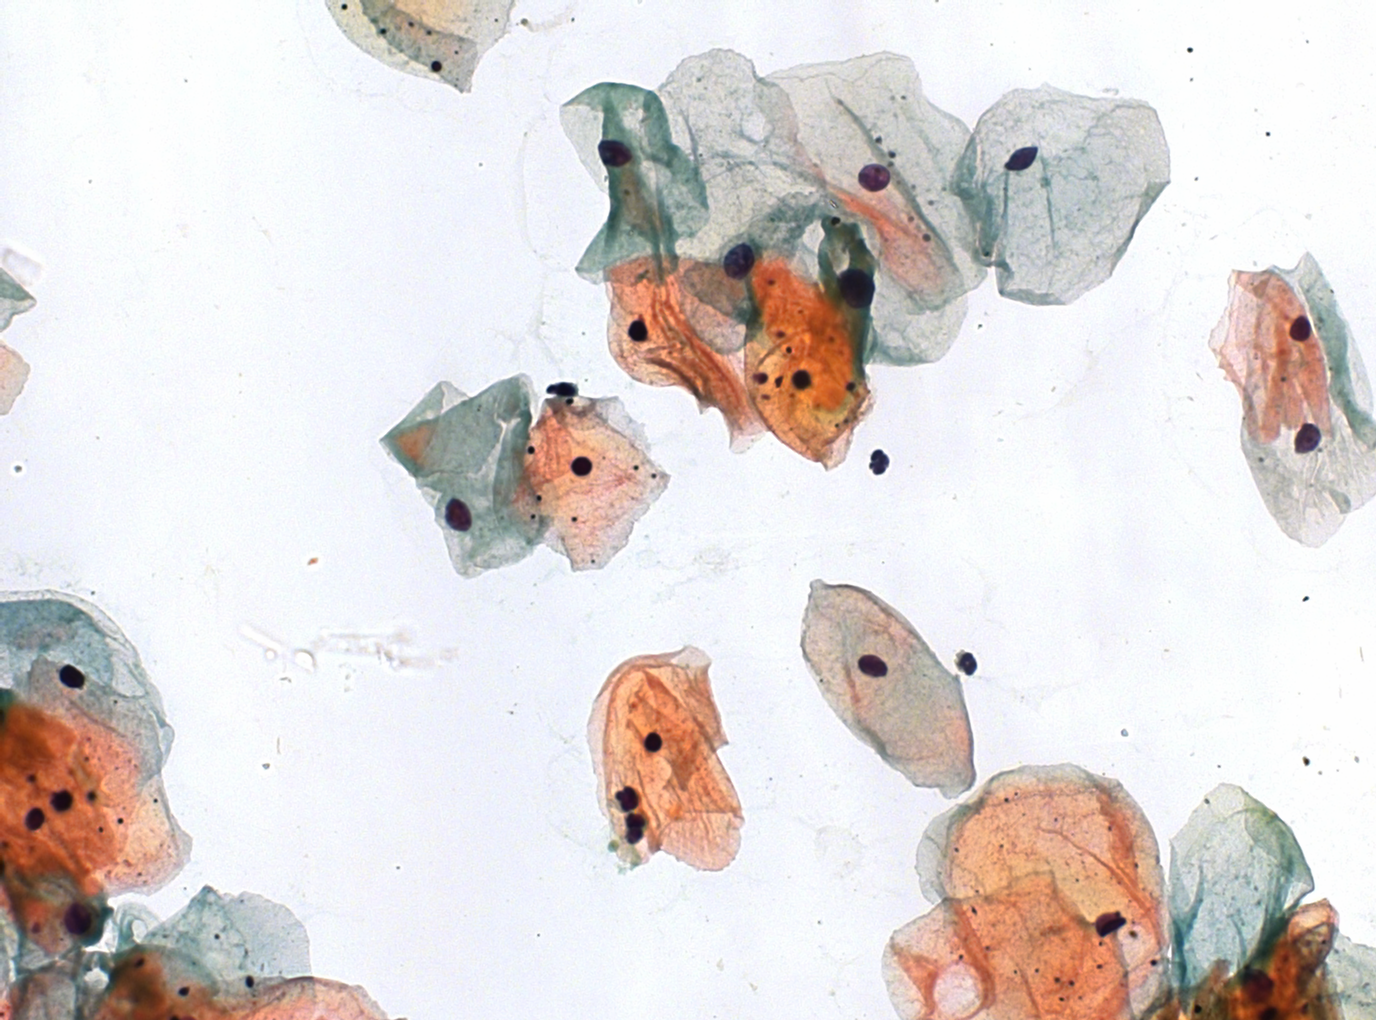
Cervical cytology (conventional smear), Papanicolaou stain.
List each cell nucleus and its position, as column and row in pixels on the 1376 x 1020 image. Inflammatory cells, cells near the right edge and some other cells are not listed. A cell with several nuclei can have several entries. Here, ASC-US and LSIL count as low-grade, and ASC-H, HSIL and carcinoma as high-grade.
Negative for intraepithelial lesion or malignancy (NILM): column 616, row 149; column 1029, row 155; column 878, row 172; column 743, row 254; column 861, row 287; column 637, row 330; column 802, row 378; column 581, row 464; column 458, row 513; column 876, row 665; column 73, row 674; column 656, row 743; column 64, row 798; column 33, row 821; column 77, row 920; column 1112, row 923; column 1261, row 987
Listed nuclei by grade: 17 NILM.
Highest grade among these cells: negative for intraepithelial lesion or malignancy (NILM).